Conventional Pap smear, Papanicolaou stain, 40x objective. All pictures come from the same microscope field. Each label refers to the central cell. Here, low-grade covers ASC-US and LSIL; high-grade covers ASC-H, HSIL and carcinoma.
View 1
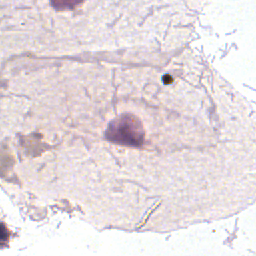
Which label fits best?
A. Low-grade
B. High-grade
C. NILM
C. NILM
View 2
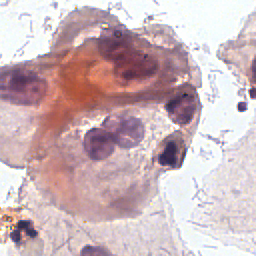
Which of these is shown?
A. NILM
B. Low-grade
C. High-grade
B. Low-grade